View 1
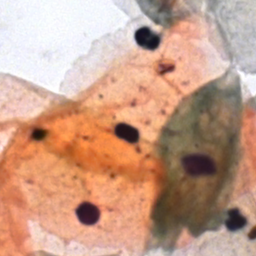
Papanicolaou-stained cervical smear at high power.
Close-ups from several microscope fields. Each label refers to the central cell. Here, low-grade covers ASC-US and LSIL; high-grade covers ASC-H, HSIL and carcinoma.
{"grade": "NILM"}
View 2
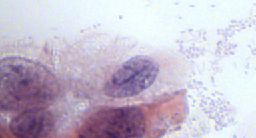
{"grade": "high-grade"}
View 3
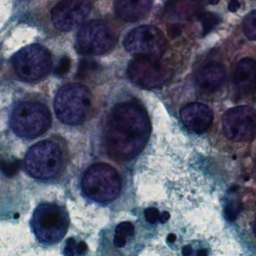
{"grade": "high-grade"}
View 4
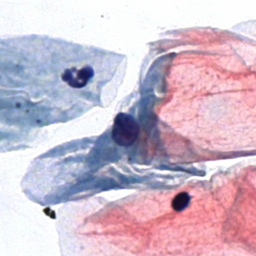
{"grade": "NILM"}